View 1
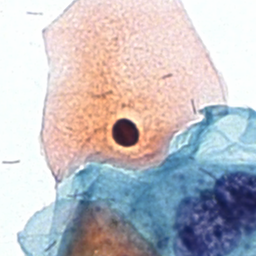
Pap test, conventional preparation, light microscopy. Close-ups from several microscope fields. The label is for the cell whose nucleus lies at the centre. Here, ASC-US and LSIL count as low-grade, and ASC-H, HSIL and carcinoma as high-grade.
Seen here: negative (NILM).
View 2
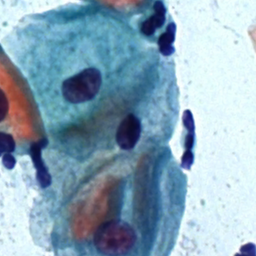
Negative (NILM).
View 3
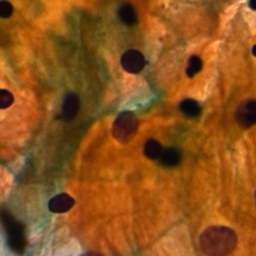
Interpretation: negative (NILM).
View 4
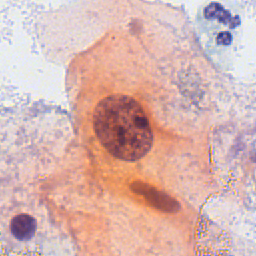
Interpretation: low-grade range, ASC-US to LSIL.
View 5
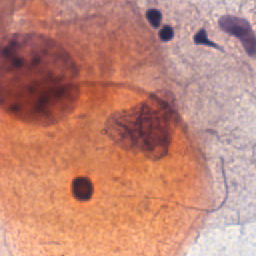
Interpretation: low-grade range, ASC-US to LSIL.
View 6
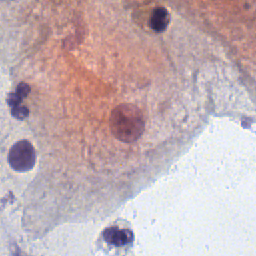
Negative (NILM).
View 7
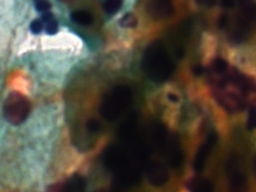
Negative (NILM).
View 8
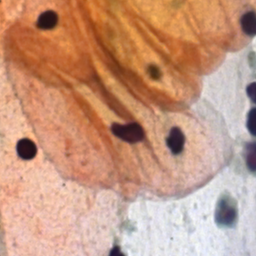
Seen here: negative (NILM).